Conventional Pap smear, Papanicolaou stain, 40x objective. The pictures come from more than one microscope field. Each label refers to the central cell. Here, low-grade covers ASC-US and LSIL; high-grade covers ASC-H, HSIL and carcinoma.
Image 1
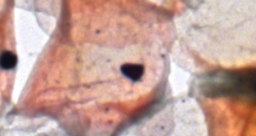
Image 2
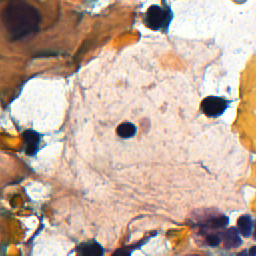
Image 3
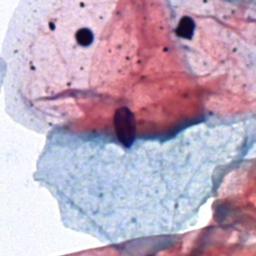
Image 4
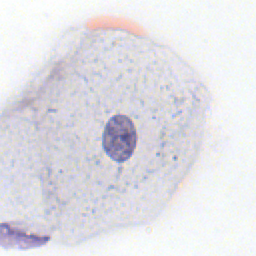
Image 1: NILM
Image 2: NILM
Image 3: NILM
Image 4: NILM